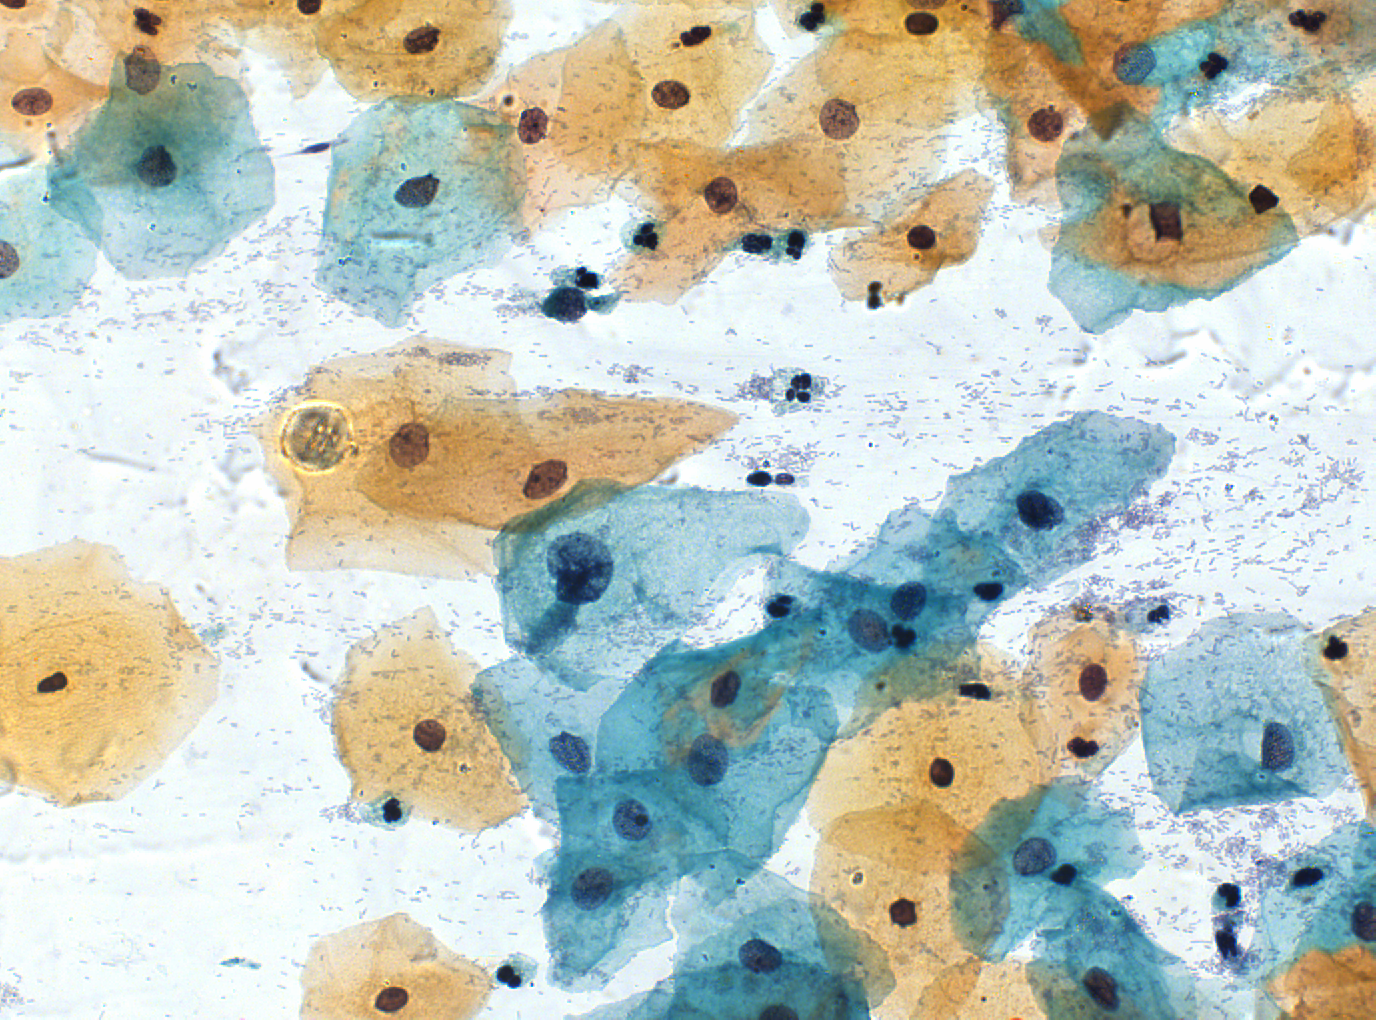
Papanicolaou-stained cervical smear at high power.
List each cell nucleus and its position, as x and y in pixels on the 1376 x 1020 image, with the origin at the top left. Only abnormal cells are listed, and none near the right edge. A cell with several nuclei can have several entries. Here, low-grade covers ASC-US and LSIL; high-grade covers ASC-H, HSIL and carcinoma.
1. Low-grade (ASC-US or LSIL): x=583, y=567
Highest grade among these cells: low-grade range, ASC-US to LSIL.